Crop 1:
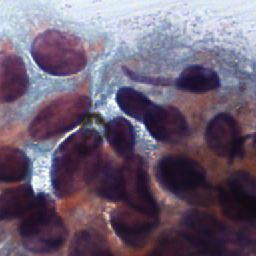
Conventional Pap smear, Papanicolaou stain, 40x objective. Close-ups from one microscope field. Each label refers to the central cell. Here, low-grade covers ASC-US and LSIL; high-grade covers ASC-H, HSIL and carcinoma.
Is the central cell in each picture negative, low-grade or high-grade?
Seen here: high-grade range, ASC-H to squamous cell carcinoma.
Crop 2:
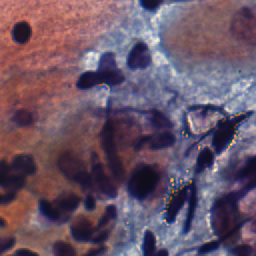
Read as negative (NILM).
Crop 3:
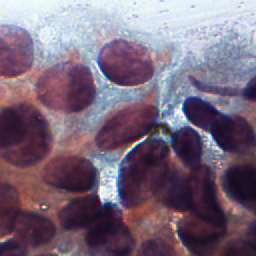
Seen here: high-grade range, ASC-H to squamous cell carcinoma.
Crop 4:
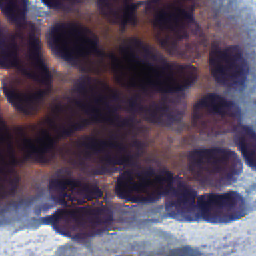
Seen here: high-grade range, ASC-H to squamous cell carcinoma.